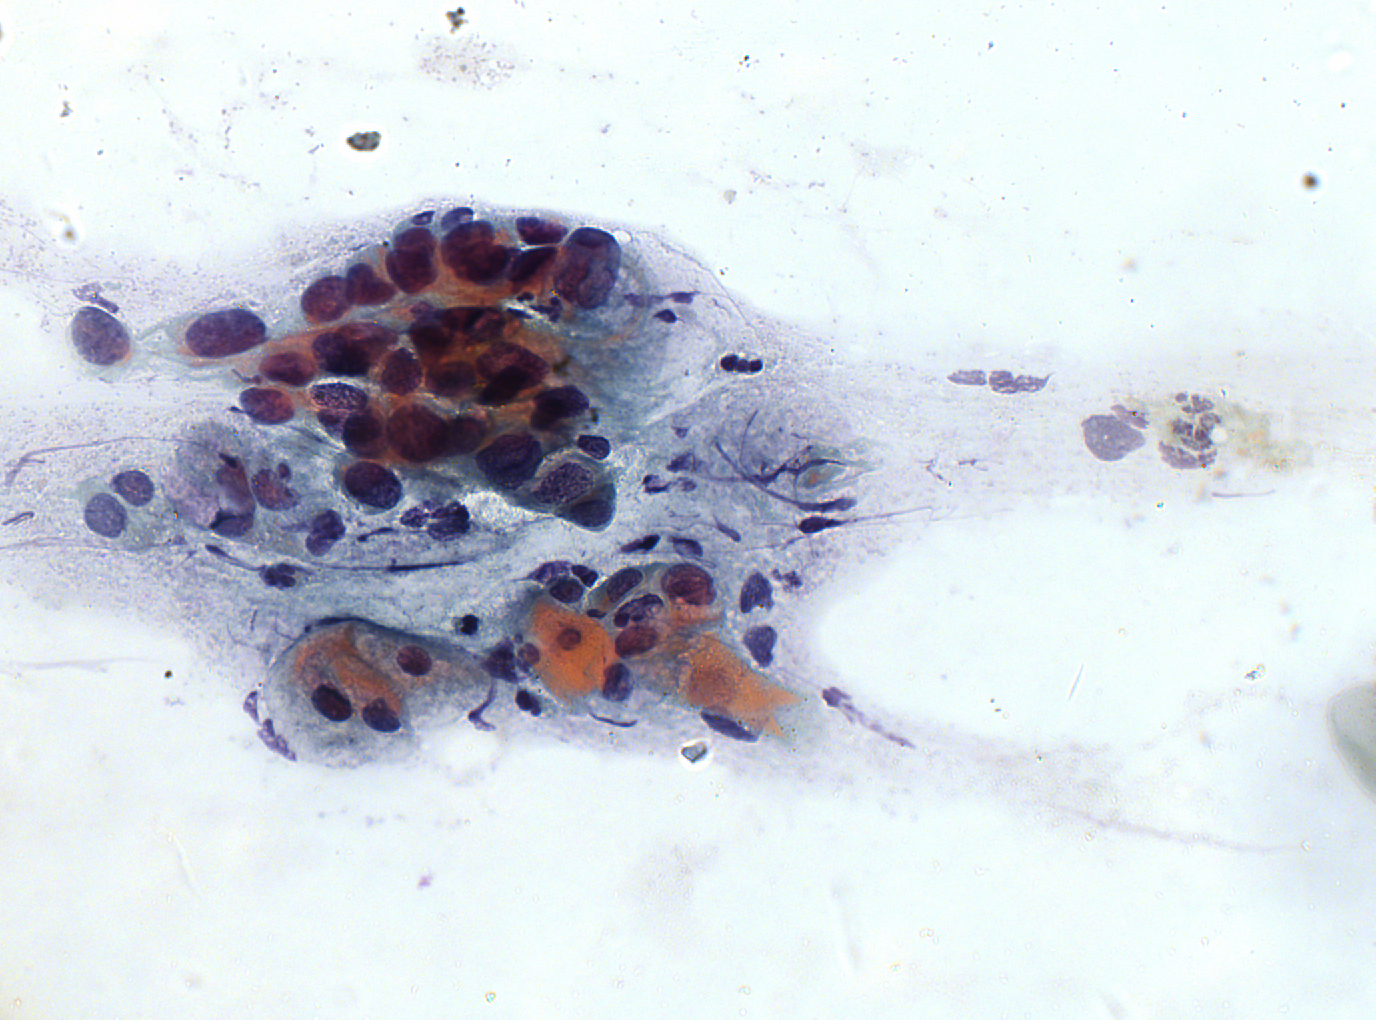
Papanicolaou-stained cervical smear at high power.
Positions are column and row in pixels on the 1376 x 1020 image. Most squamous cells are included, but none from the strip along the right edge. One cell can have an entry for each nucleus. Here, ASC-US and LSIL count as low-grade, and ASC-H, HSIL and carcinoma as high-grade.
- column 542, row 224: high-grade
- column 462, row 235: high-grade
- column 420, row 237: high-grade
- column 588, row 237: high-grade
- column 485, row 259: high-grade
- column 418, row 264: high-grade
- column 408, row 267: high-grade
- column 525, row 269: high-grade
- column 573, row 274: high-grade
- column 595, row 285: high-grade
- column 368, row 289: high-grade
- column 339, row 296: high-grade
- column 98, row 327: high-grade
- column 359, row 339: high-grade
- column 228, row 341: high-grade
- column 437, row 347: high-grade
- column 340, row 359: high-grade
- column 510, row 359: high-grade
- column 290, row 370: high-grade
- column 462, row 370: high-grade
- column 508, row 381: high-grade
- column 278, row 395: high-grade
- column 345, row 400: high-grade
- column 562, row 402: high-grade
- column 422, row 432: high-grade
- column 459, row 435: high-grade
- column 359, row 439: high-grade
- column 505, row 451: high-grade
- column 518, row 466: high-grade
- column 568, row 475: high-grade
- column 282, row 476: high-grade
- column 377, row 484: high-grade
- column 239, row 485: high-grade
- column 133, row 490: NILM
- column 592, row 509: high-grade
- column 108, row 516: NILM
- column 234, row 518: high-grade
- column 330, row 532: high-grade
- column 624, row 585: high-grade
- column 685, row 587: high-grade
- column 645, row 603: high-grade
- column 579, row 635: NILM
- column 639, row 645: high-grade
- column 409, row 664: NILM
- column 622, row 684: NILM
- column 339, row 705: NILM
- column 380, row 715: NILM
Listed nuclei by grade: 40 high-grade and 7 NILM.
Most severe finding listed: high-grade squamous abnormality (ASC-H, HSIL or carcinoma).